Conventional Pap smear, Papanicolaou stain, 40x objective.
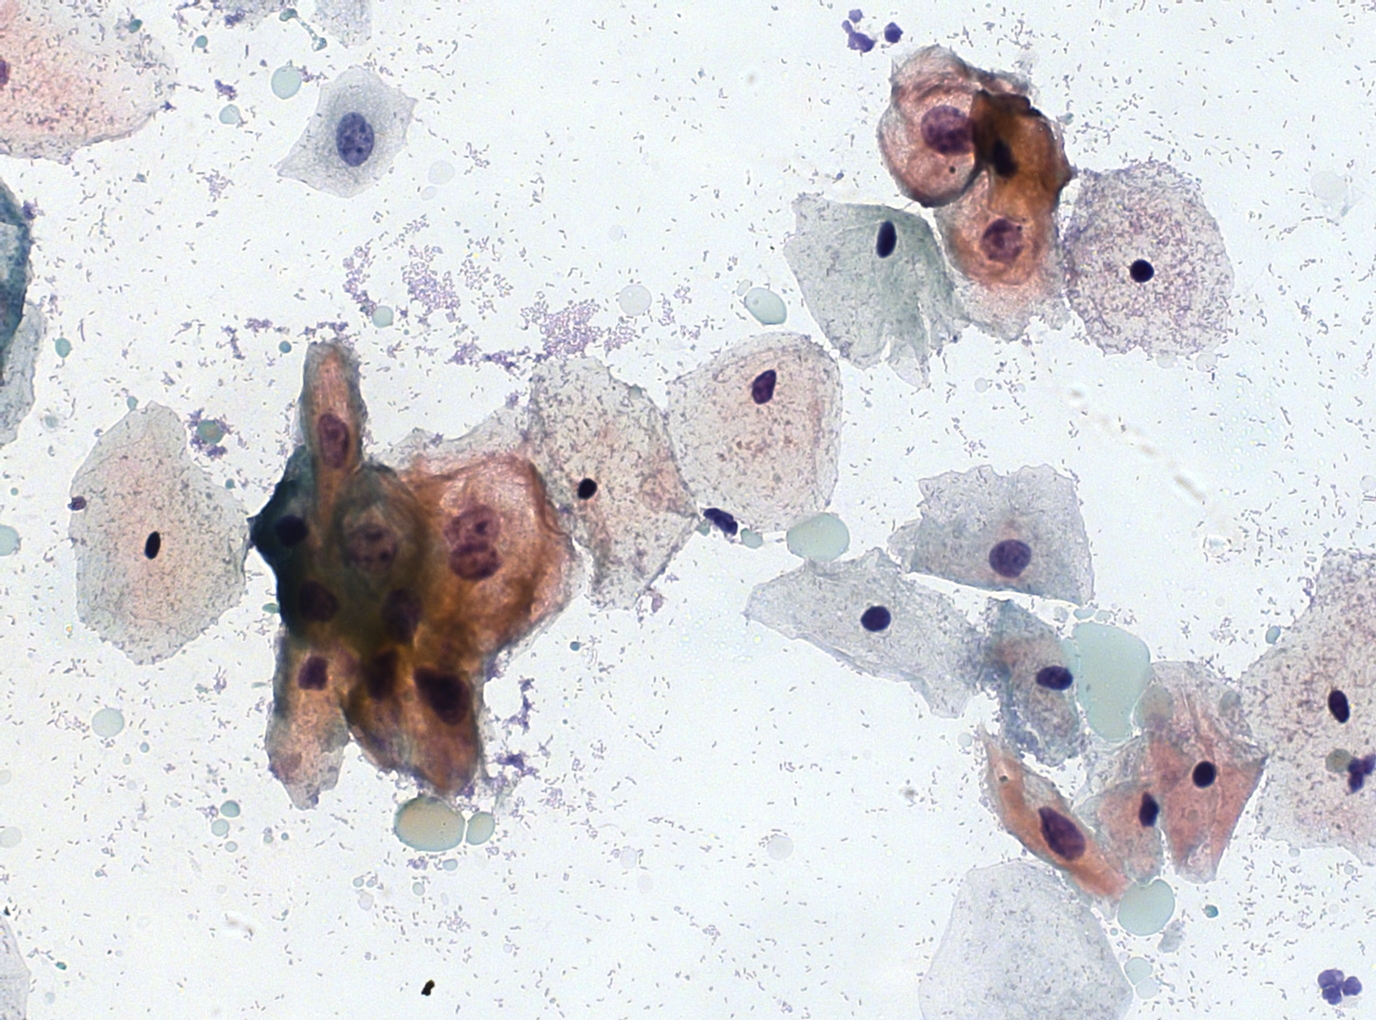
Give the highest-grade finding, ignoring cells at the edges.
Low-grade (ASC-US or LSIL).
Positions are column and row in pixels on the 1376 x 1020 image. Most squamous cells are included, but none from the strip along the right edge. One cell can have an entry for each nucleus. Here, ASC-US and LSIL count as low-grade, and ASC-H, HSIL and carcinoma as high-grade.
Low-grade range, ASC-US to LSIL: column 949, row 128; column 357, row 138; column 1003, row 157; column 997, row 241; column 334, row 433; column 480, row 527; column 375, row 546; column 470, row 558; column 322, row 602; column 402, row 610; column 377, row 670; column 312, row 671; column 453, row 696; column 1058, row 832
Negative (NILM): column 884, row 240; column 1140, row 268; column 762, row 387; column 582, row 488; column 297, row 526; column 155, row 547; column 1009, row 554; column 873, row 616; column 1060, row 673; column 1204, row 768; column 1149, row 810
Listed nuclei by grade: 14 low-grade and 11 NILM.